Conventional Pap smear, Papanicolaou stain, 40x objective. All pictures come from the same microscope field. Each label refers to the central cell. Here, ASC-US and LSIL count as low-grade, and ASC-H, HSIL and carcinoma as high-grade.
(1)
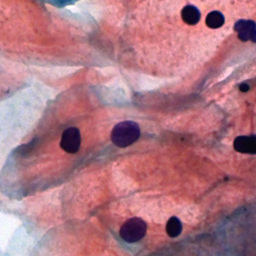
{"grade": "NILM"}
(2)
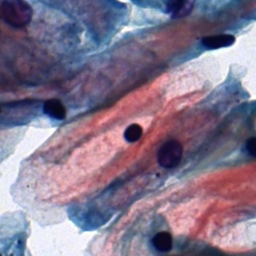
{"grade": "NILM"}
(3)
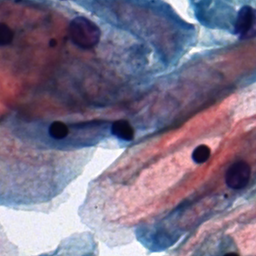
{"grade": "NILM"}
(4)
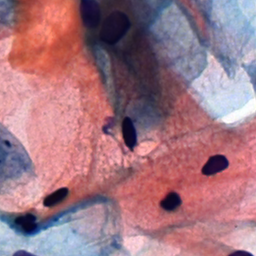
{"grade": "NILM"}
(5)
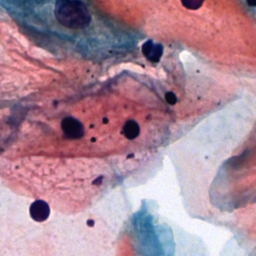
{"grade": "NILM"}
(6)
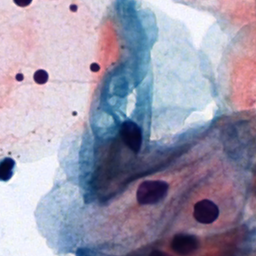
{"grade": "NILM"}
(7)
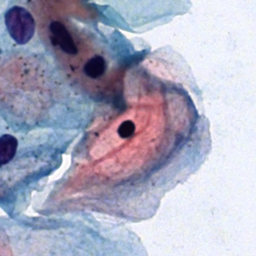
{"grade": "NILM"}
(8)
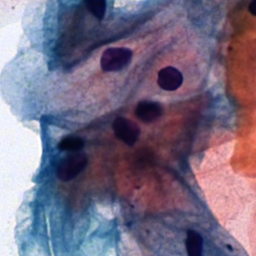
{"grade": "NILM"}